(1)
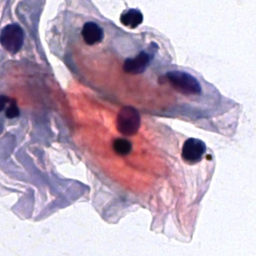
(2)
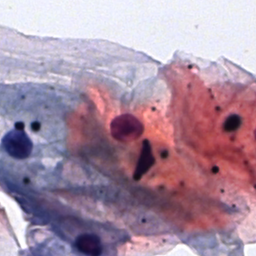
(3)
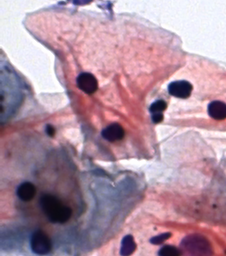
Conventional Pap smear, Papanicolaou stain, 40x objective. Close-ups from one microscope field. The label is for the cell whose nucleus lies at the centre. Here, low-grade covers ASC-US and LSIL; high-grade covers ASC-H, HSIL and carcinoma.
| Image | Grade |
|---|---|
| 1 | negative (NILM) |
| 2 | negative (NILM) |
| 3 | negative (NILM) |